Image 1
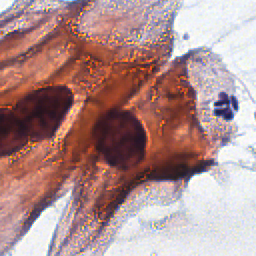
Papanicolaou-stained cervical smear at high power.
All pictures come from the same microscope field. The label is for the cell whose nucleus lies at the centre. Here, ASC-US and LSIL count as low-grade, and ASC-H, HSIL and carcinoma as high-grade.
{"grade": "low-grade"}
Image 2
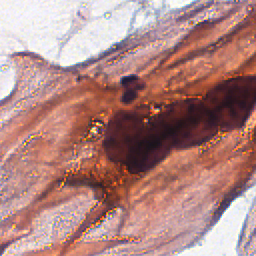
{"grade": "low-grade"}
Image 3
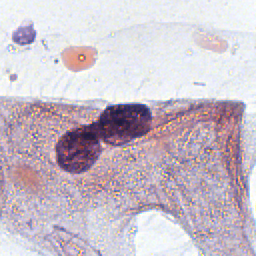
{"grade": "low-grade"}